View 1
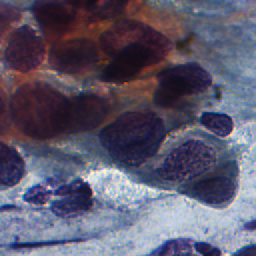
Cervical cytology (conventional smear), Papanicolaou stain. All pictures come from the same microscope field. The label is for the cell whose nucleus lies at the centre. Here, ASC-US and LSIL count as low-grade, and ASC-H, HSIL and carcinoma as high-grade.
{"grade": "high-grade"}
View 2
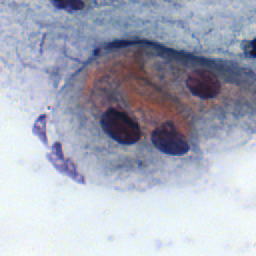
{"grade": "NILM"}
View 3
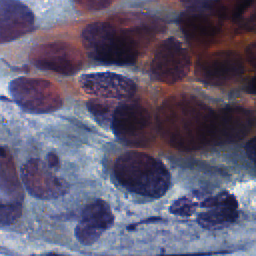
{"grade": "high-grade"}
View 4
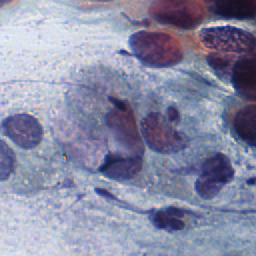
{"grade": "high-grade"}
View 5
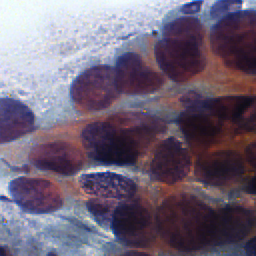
{"grade": "high-grade"}